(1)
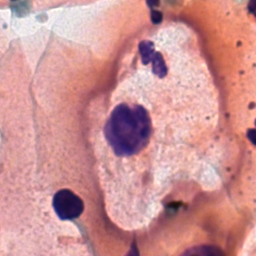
Papanicolaou-stained cervical smear at high power.
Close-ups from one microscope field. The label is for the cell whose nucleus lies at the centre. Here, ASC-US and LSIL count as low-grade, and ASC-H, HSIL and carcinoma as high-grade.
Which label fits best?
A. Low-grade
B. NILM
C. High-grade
A. Low-grade
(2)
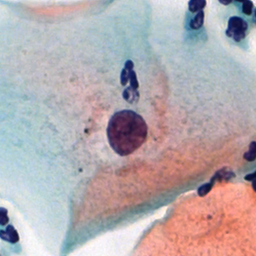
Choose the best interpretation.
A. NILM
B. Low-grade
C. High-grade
A. NILM